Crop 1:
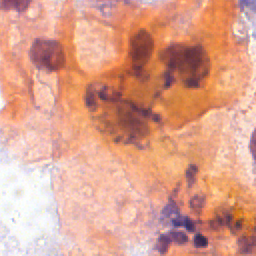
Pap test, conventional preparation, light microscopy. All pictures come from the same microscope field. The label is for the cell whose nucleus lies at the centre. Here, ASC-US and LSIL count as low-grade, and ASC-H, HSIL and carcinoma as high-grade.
Seen here: negative for intraepithelial lesion or malignancy (NILM).
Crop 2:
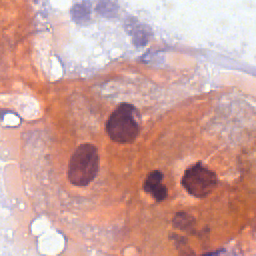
Seen here: negative for intraepithelial lesion or malignancy (NILM).
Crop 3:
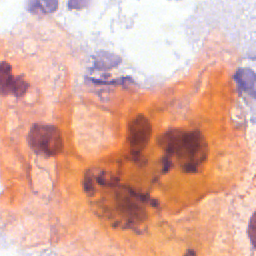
Classified as negative for intraepithelial lesion or malignancy (NILM).
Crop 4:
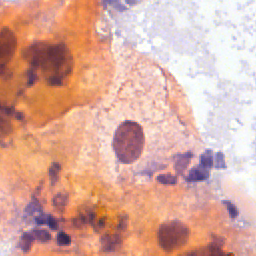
Classified as negative for intraepithelial lesion or malignancy (NILM).
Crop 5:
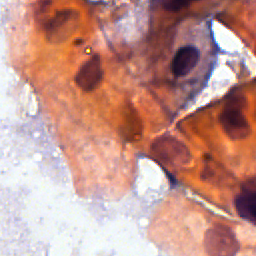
Negative for intraepithelial lesion or malignancy (NILM).
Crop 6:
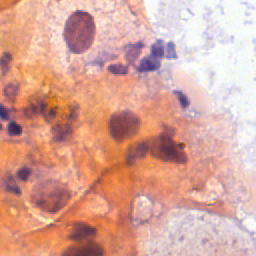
Seen here: negative for intraepithelial lesion or malignancy (NILM).